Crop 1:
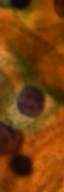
Pap test, conventional preparation, light microscopy.
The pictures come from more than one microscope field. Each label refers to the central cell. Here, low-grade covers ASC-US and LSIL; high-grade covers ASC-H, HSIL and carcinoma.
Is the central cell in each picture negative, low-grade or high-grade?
Interpretation: NILM.
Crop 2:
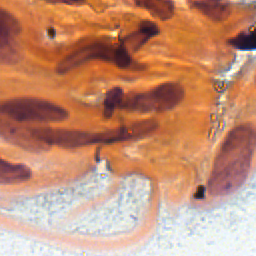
Read as low-grade.
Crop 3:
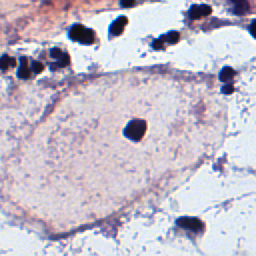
Seen here: NILM.
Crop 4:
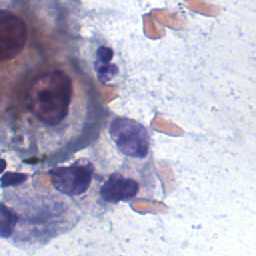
Read as NILM.
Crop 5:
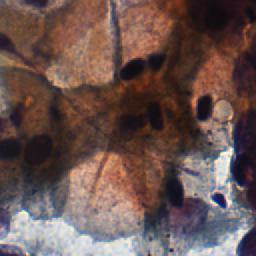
Read as NILM.
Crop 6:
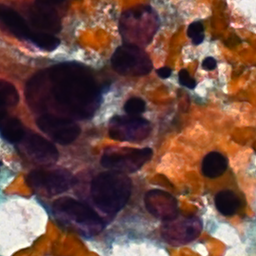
Read as high-grade squamous abnormality (ASC-H, HSIL or carcinoma).
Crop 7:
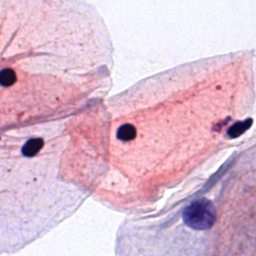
Seen here: NILM.
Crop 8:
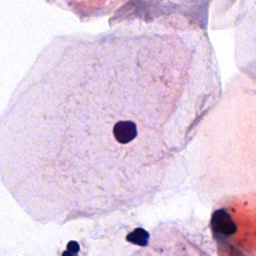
Seen here: NILM.